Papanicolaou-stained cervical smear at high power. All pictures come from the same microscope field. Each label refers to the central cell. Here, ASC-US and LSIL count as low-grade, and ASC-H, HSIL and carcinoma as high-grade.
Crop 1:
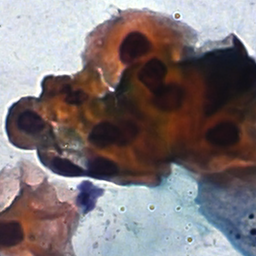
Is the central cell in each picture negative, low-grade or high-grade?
Seen here: atypical or low-grade squamous change (ASC-US or LSIL).
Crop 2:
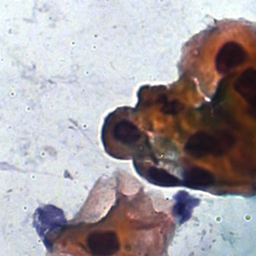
Atypical or low-grade squamous change (ASC-US or LSIL).
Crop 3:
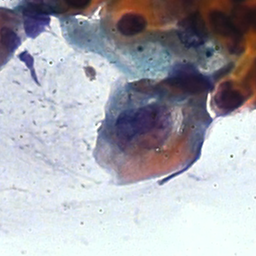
Seen here: atypical or low-grade squamous change (ASC-US or LSIL).
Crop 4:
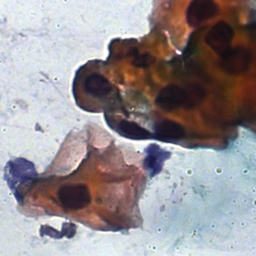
Read as atypical or low-grade squamous change (ASC-US or LSIL).
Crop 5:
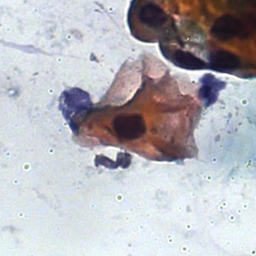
Classified as atypical or low-grade squamous change (ASC-US or LSIL).